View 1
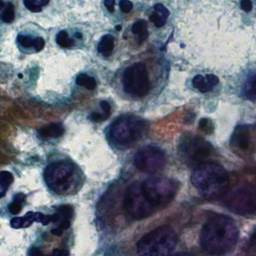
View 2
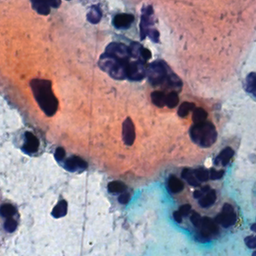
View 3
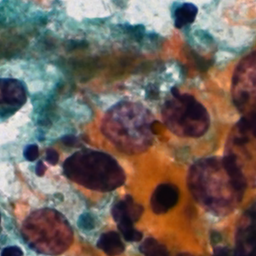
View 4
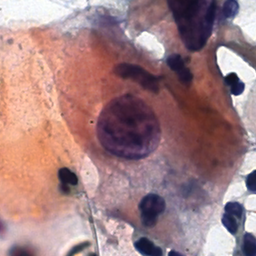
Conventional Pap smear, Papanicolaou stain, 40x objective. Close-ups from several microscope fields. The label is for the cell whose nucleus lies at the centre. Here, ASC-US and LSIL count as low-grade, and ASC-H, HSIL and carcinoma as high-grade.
View 1: high-grade (ASC-H or worse)
View 2: negative (NILM)
View 3: high-grade (ASC-H or worse)
View 4: low-grade range, ASC-US to LSIL